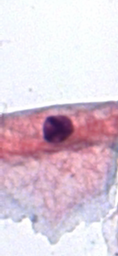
Conventional Pap smear, Papanicolaou stain, 40x objective.
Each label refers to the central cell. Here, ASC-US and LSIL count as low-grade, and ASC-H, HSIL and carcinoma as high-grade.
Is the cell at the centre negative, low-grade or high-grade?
NILM.